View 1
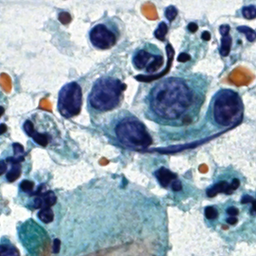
Pap test, conventional preparation, light microscopy.
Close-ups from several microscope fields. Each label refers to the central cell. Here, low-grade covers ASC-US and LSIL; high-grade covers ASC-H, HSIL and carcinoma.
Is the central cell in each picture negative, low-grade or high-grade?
Seen here: high-grade squamous abnormality (ASC-H, HSIL or carcinoma).
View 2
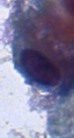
Interpretation: negative (NILM).
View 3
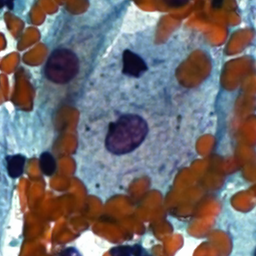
Interpretation: negative (NILM).
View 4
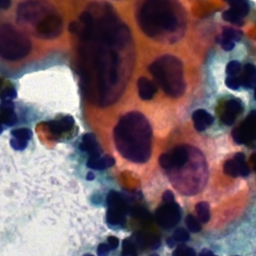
Read as high-grade squamous abnormality (ASC-H, HSIL or carcinoma).